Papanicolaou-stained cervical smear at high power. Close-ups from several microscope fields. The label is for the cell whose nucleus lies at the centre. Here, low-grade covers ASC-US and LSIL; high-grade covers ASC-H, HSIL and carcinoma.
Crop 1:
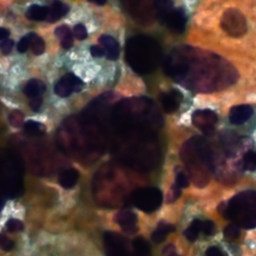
Read as high-grade (ASC-H or worse).
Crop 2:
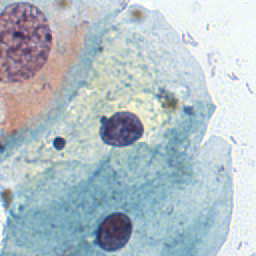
Seen here: negative for intraepithelial lesion or malignancy (NILM).
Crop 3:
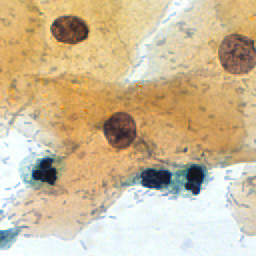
Interpretation: negative for intraepithelial lesion or malignancy (NILM).
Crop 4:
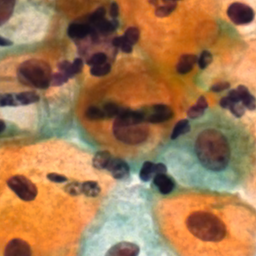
Negative for intraepithelial lesion or malignancy (NILM).
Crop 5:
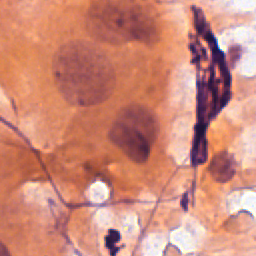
Classified as low-grade (ASC-US or LSIL).